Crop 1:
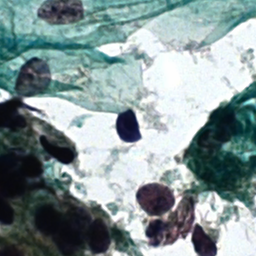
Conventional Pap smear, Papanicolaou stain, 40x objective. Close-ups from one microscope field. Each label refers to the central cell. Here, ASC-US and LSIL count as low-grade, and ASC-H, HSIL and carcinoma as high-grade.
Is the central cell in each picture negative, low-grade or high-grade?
Read as high-grade squamous abnormality (ASC-H, HSIL or carcinoma).
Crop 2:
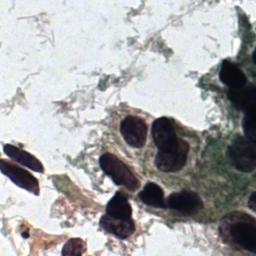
Classified as high-grade squamous abnormality (ASC-H, HSIL or carcinoma).
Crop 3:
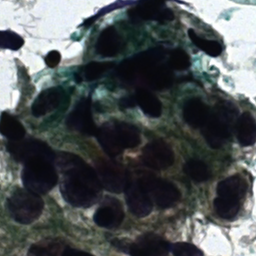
Interpretation: high-grade squamous abnormality (ASC-H, HSIL or carcinoma).
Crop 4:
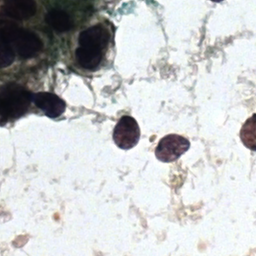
High-grade squamous abnormality (ASC-H, HSIL or carcinoma).
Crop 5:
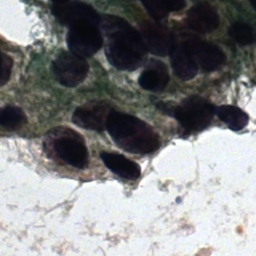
Read as high-grade squamous abnormality (ASC-H, HSIL or carcinoma).
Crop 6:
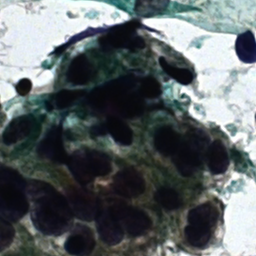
Classified as high-grade squamous abnormality (ASC-H, HSIL or carcinoma).
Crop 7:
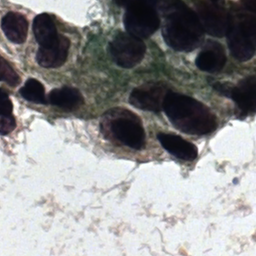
Seen here: high-grade squamous abnormality (ASC-H, HSIL or carcinoma).
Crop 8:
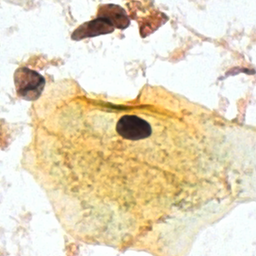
Seen here: NILM.